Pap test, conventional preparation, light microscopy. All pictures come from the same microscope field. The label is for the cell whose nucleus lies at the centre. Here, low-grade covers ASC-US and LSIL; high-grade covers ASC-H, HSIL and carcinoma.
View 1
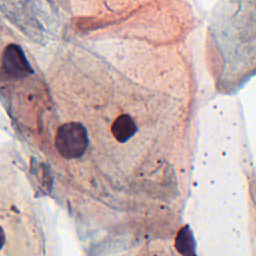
Seen here: negative (NILM).
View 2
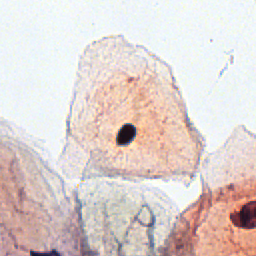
Classified as negative (NILM).
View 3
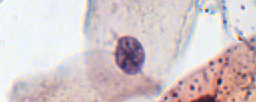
Seen here: negative (NILM).
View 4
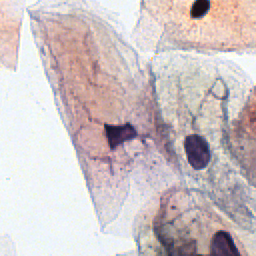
Seen here: negative (NILM).
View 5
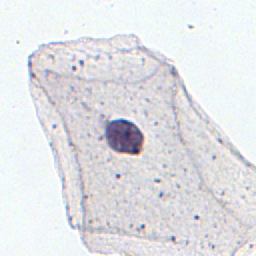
Seen here: negative (NILM).